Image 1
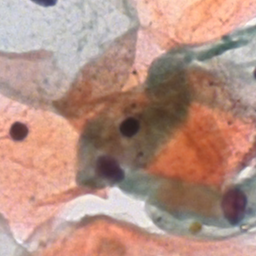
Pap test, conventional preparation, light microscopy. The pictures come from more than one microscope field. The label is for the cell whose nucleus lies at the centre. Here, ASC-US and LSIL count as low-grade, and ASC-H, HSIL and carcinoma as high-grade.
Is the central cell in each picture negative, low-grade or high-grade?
Interpretation: negative for intraepithelial lesion or malignancy (NILM).
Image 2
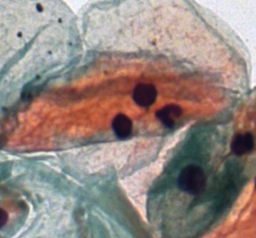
Negative for intraepithelial lesion or malignancy (NILM).
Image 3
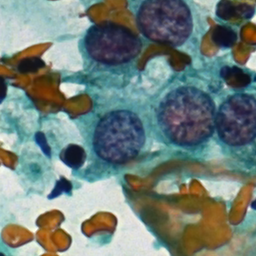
Read as high-grade.
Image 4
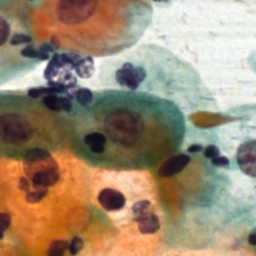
Read as negative for intraepithelial lesion or malignancy (NILM).
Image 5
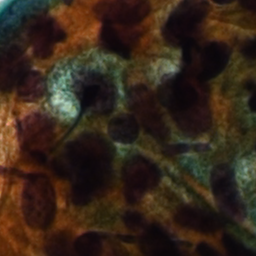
Read as high-grade.
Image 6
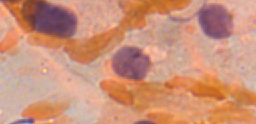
Seen here: negative for intraepithelial lesion or malignancy (NILM).